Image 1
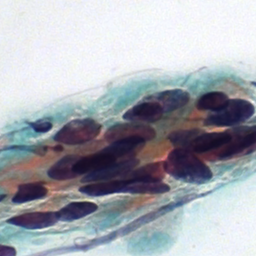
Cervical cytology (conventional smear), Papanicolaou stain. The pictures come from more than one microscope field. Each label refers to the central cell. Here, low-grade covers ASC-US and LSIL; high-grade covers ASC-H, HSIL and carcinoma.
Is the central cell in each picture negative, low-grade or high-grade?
Classified as high-grade (ASC-H or worse).
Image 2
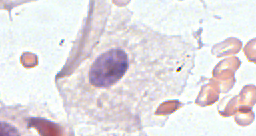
Classified as negative (NILM).
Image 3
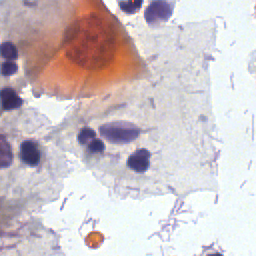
Negative (NILM).
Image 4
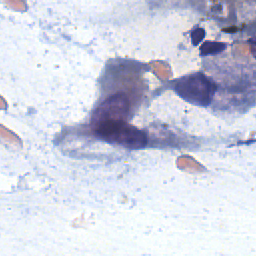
Seen here: negative (NILM).
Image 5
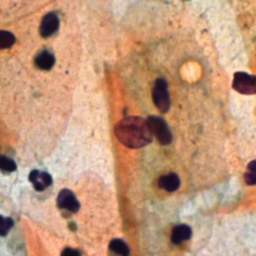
Negative (NILM).